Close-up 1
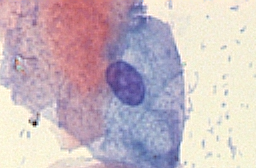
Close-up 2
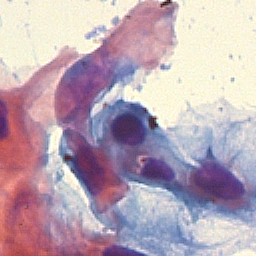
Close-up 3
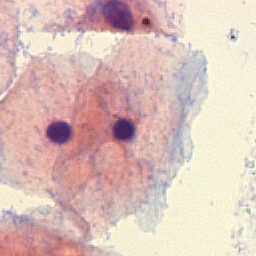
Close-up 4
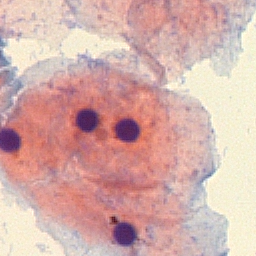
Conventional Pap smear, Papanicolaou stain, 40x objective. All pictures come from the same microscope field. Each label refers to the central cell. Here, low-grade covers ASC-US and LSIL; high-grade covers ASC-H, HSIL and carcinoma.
Close-up 1: atypical or low-grade squamous change (ASC-US or LSIL)
Close-up 2: atypical or low-grade squamous change (ASC-US or LSIL)
Close-up 3: NILM
Close-up 4: NILM